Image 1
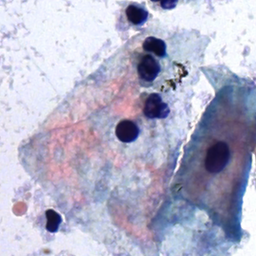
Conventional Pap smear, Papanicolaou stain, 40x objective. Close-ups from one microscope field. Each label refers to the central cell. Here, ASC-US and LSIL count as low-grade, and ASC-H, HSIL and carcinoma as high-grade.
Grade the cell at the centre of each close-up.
Seen here: negative for intraepithelial lesion or malignancy (NILM).
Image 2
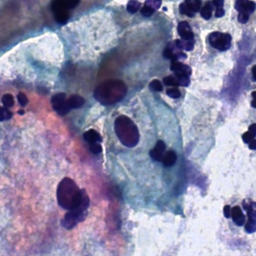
Interpretation: negative for intraepithelial lesion or malignancy (NILM).
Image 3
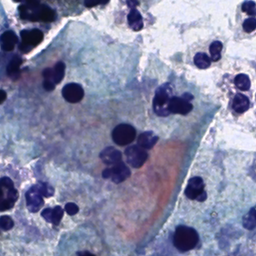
Classified as negative for intraepithelial lesion or malignancy (NILM).
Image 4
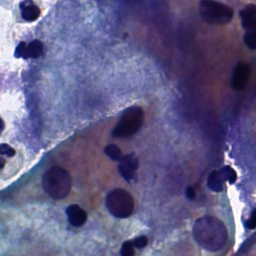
Interpretation: negative for intraepithelial lesion or malignancy (NILM).
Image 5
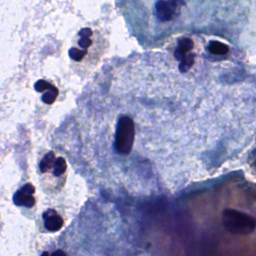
Seen here: negative for intraepithelial lesion or malignancy (NILM).